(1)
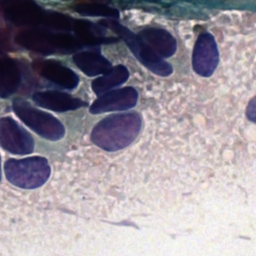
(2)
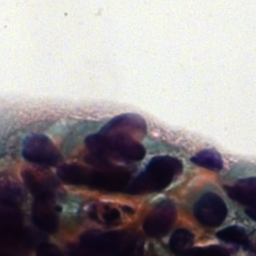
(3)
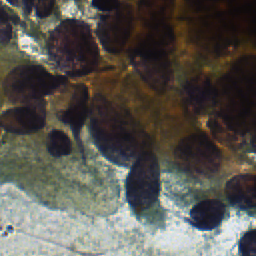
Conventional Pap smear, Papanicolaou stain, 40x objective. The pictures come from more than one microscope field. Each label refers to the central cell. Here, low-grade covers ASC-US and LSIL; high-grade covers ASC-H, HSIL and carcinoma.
Image 1: high-grade squamous abnormality (ASC-H, HSIL or carcinoma)
Image 2: high-grade squamous abnormality (ASC-H, HSIL or carcinoma)
Image 3: high-grade squamous abnormality (ASC-H, HSIL or carcinoma)